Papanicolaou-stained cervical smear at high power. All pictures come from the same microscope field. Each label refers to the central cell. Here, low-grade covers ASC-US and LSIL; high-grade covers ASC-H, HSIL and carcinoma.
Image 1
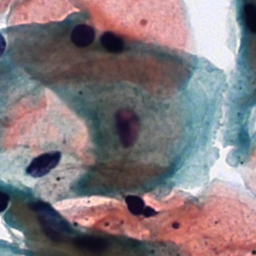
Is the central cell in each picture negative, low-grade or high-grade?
Negative for intraepithelial lesion or malignancy (NILM).
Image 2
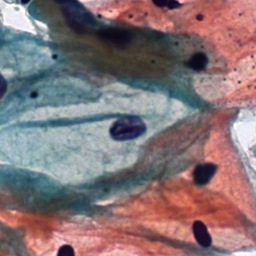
Read as negative for intraepithelial lesion or malignancy (NILM).
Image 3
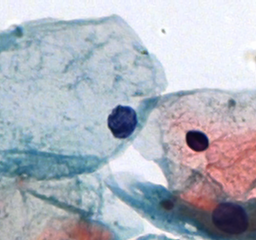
Read as negative for intraepithelial lesion or malignancy (NILM).
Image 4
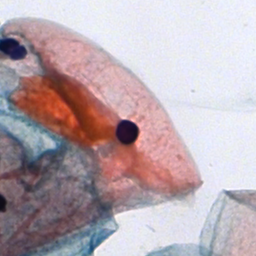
Seen here: negative for intraepithelial lesion or malignancy (NILM).
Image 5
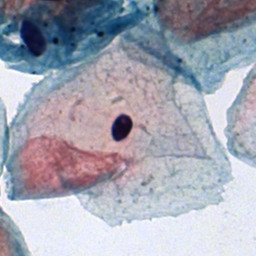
Read as negative for intraepithelial lesion or malignancy (NILM).
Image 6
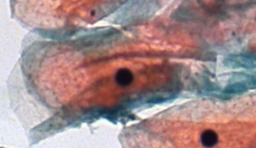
Seen here: negative for intraepithelial lesion or malignancy (NILM).